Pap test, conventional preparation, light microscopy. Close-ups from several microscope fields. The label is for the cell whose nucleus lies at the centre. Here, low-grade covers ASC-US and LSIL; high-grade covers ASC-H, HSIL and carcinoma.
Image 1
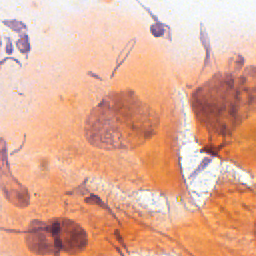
{"grade": "low-grade"}
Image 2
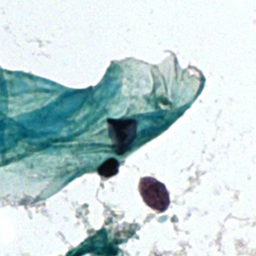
{"grade": "NILM"}
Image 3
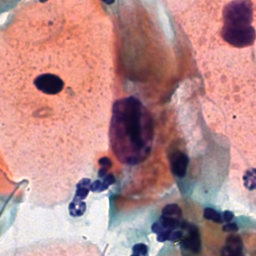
{"grade": "low-grade"}
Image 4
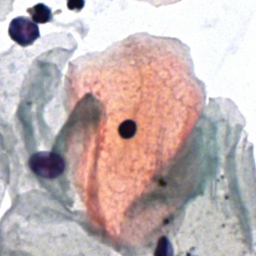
{"grade": "NILM"}
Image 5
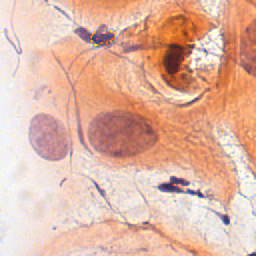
{"grade": "low-grade"}